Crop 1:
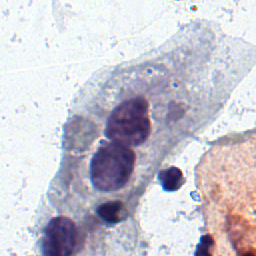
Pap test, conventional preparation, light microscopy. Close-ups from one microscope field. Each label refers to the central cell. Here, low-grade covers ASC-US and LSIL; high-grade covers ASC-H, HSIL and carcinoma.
Read as low-grade.
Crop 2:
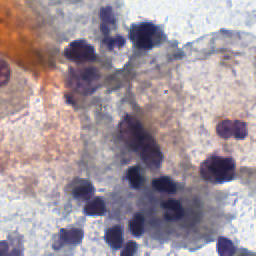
Classified as negative for intraepithelial lesion or malignancy (NILM).
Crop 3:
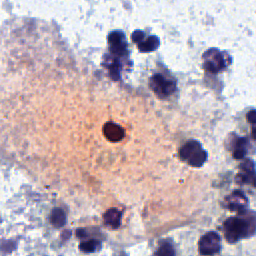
Interpretation: negative for intraepithelial lesion or malignancy (NILM).
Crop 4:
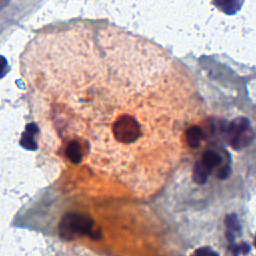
Seen here: negative for intraepithelial lesion or malignancy (NILM).
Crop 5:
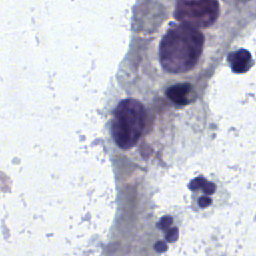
Interpretation: low-grade.
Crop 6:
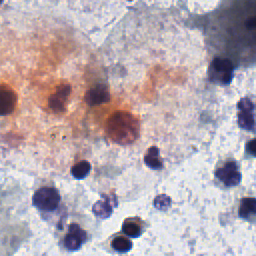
Interpretation: negative for intraepithelial lesion or malignancy (NILM).